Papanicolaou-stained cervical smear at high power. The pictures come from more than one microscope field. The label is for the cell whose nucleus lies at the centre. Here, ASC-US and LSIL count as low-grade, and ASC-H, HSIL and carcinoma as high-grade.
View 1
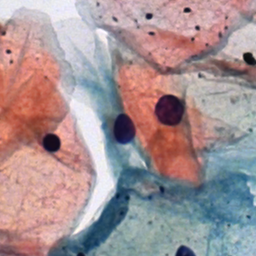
Grade: negative (NILM)
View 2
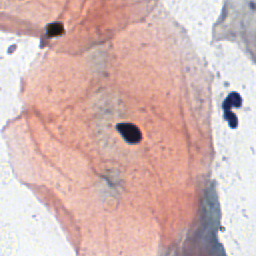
Grade: negative (NILM)
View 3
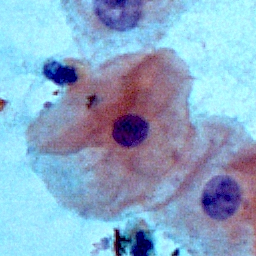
Grade: negative (NILM)
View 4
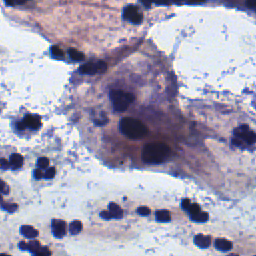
Grade: negative (NILM)
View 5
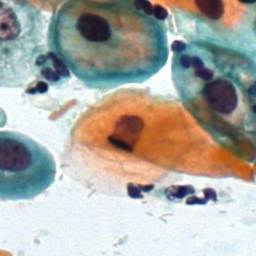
Grade: negative (NILM)